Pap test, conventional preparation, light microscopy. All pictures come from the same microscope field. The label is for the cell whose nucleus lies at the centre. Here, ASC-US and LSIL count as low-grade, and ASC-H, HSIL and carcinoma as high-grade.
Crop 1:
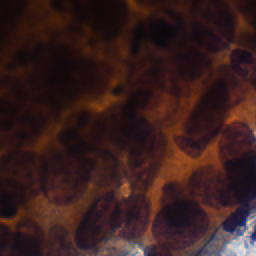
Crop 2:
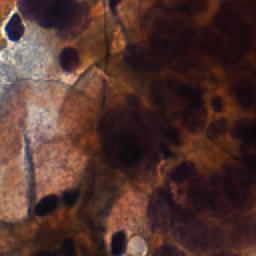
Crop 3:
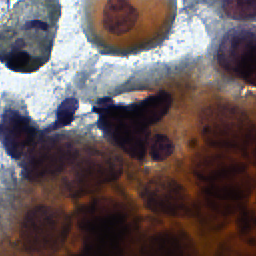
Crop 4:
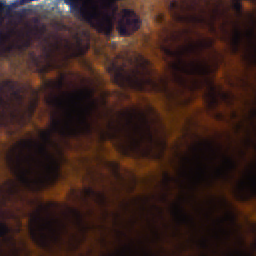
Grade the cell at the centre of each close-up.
Crop 1: high-grade
Crop 2: high-grade
Crop 3: high-grade
Crop 4: high-grade